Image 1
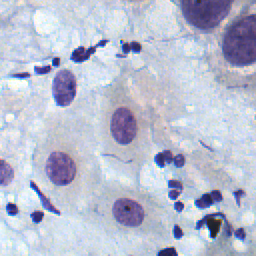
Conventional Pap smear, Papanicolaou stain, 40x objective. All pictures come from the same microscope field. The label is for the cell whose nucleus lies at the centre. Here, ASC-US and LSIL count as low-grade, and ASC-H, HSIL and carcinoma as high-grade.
Grade: NILM
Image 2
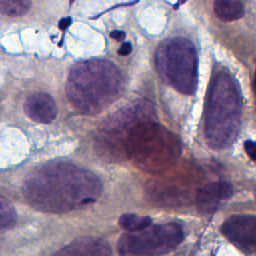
Grade: high-grade (ASC-H or worse)
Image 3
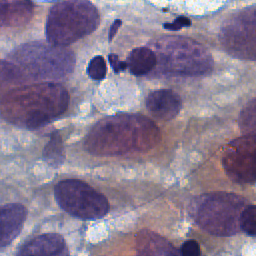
Grade: high-grade (ASC-H or worse)
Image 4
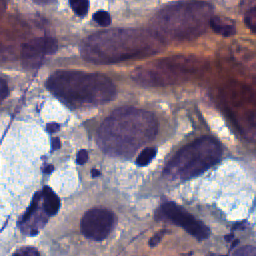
Grade: high-grade (ASC-H or worse)
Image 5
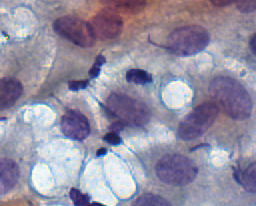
Grade: NILM